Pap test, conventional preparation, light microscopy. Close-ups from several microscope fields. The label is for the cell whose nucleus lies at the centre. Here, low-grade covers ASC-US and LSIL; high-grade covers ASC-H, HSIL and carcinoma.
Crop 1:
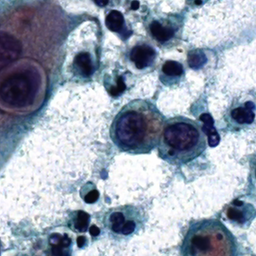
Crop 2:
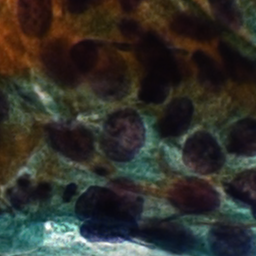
Crop 1: high-grade range, ASC-H to squamous cell carcinoma
Crop 2: high-grade range, ASC-H to squamous cell carcinoma